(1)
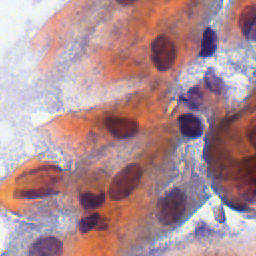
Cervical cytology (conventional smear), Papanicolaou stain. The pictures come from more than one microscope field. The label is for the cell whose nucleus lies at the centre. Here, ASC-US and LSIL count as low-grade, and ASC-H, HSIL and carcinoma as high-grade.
Grade: negative (NILM)
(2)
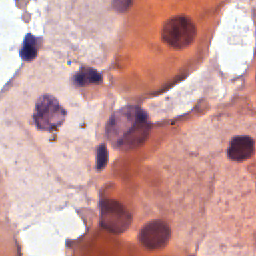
Grade: atypical or low-grade squamous change (ASC-US or LSIL)
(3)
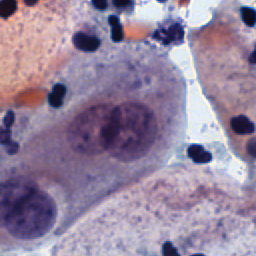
Grade: atypical or low-grade squamous change (ASC-US or LSIL)
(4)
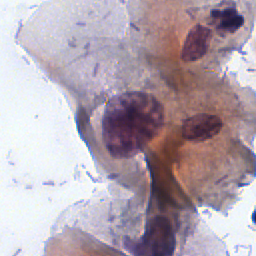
Grade: atypical or low-grade squamous change (ASC-US or LSIL)
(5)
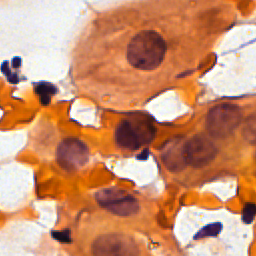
Grade: negative (NILM)
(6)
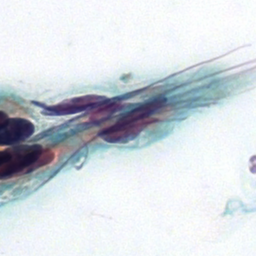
Grade: high-grade
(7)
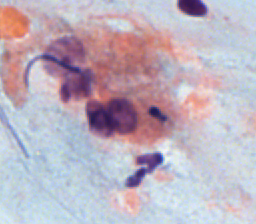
Grade: negative (NILM)
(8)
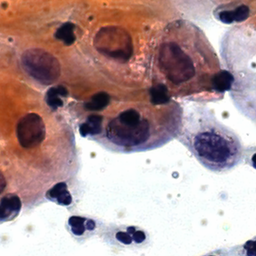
Grade: negative (NILM)